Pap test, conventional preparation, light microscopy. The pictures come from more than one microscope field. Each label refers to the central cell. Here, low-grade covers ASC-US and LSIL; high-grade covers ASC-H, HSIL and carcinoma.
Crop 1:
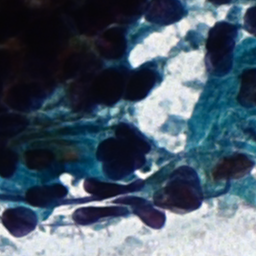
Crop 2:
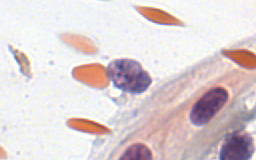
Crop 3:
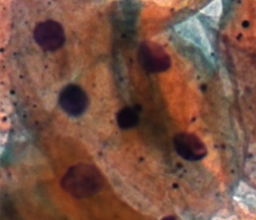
{"crop_1": "high-grade", "crop_2": "NILM", "crop_3": "NILM"}